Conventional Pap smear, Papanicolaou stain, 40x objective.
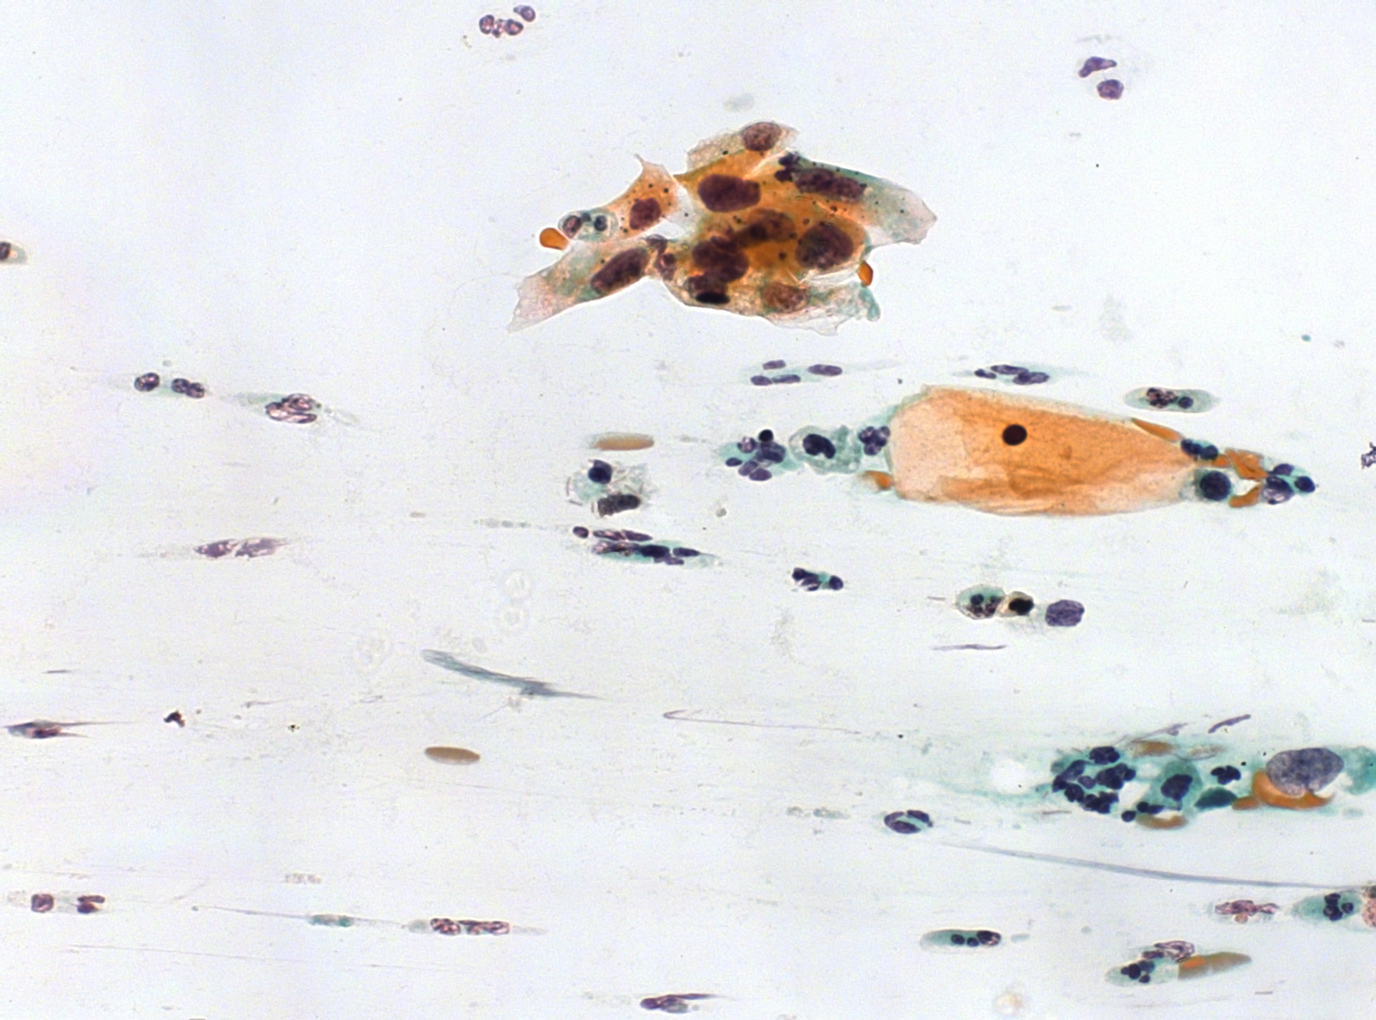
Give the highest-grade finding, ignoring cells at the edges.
High-grade squamous abnormality (ASC-H, HSIL or carcinoma).
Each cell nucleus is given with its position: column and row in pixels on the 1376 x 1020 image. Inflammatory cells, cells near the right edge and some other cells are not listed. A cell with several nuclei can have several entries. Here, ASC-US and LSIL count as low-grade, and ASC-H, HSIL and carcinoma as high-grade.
High-grade squamous abnormality (ASC-H, HSIL or carcinoma): column 758, row 132; column 813, row 177; column 839, row 186; column 725, row 192; column 645, row 215; column 780, row 224; column 816, row 251; column 624, row 257; column 719, row 257; column 785, row 299
Negative for intraepithelial lesion or malignancy (NILM): column 1013, row 431; column 1175, row 786
Listed nuclei by grade: 10 high-grade and 2 NILM.